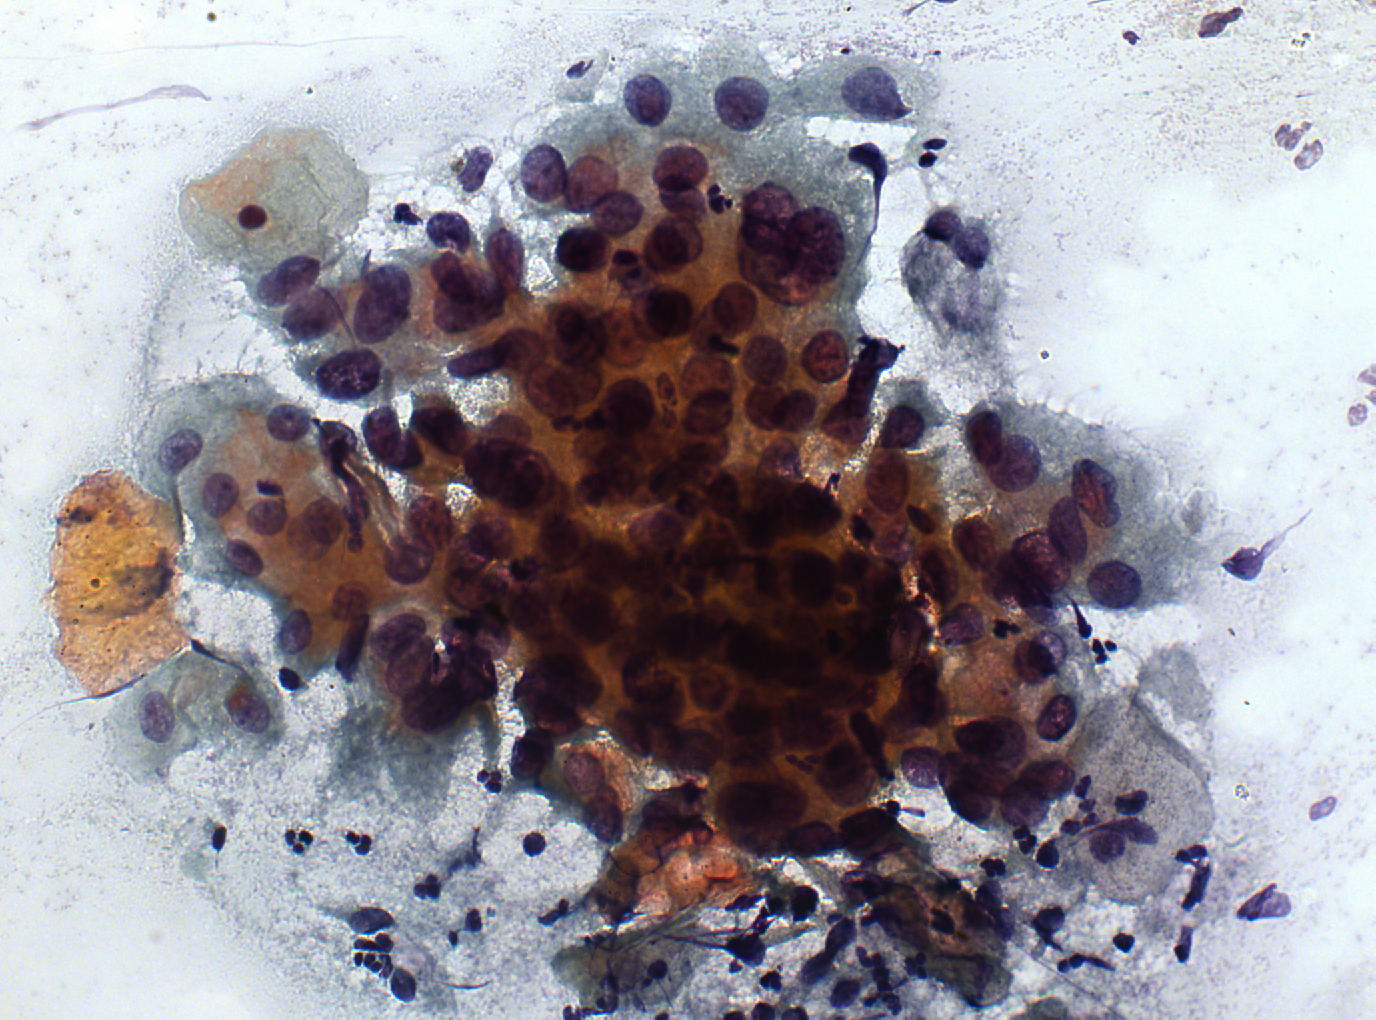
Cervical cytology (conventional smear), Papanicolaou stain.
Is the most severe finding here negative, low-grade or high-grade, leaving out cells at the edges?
High-grade (ASC-H or worse).
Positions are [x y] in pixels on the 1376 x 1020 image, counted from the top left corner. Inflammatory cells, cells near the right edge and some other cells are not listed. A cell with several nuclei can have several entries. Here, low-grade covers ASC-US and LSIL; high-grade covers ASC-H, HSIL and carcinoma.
High-grade (ASC-H or worse): [874 95]; [643 102]; [739 102]; [540 164]; [688 170]; [588 172]; [687 203]; [780 208]; [623 209]; [807 238]; [683 239]; [659 243]; [584 249]; [764 255]; [507 258]; [288 270]; [454 277]; [788 284]; [387 290]; [469 297]; [670 305]; [339 310]; [380 319]; [590 332]; [527 349]; [833 351]; [493 359]; [770 361]; [352 368]; [704 376]; [574 380]; [558 393]; [770 398]; [717 403]; [897 422]; [843 424]; [383 425]; [447 425]; [985 428]; [1017 459]; [624 471]; [897 478]; [517 483]; [1097 484]; [779 497]; [807 506]; [435 513]; [1077 533]; [655 535]; [980 537]; [569 538]; [903 540]; [492 545]; [720 547]; [625 556]; [417 557]; [1058 560]; [643 561]; [479 571]; [1013 574]; [952 579]; [815 582]; [1113 583]; [1039 589]; [395 623]; [970 623]; [495 630]; [1033 659]; [802 664]; [408 667]; [473 672]; [568 678]; [712 682]; [829 689]; [925 693]; [669 700]; [414 705]; [807 713]; [563 717]; [1059 719]; [629 729]; [1008 741]; [695 753]; [527 757]; [587 765]; [912 766]; [1059 776]; [852 777]; [990 780]; [792 796]; [975 799]; [749 801]; [1025 805]; [603 813]; [879 839]; [810 842]
Low-grade (ASC-US or LSIL): [292 425]; [188 448]; [223 483]; [260 520]; [324 520]; [304 530]; [252 558]; [337 597]; [297 628]; [245 708]; [167 713]
Negative (NILM): [249 213]; [945 217]; [975 245]; [1135 802]; [948 926]; [660 962]
Listed nuclei by grade: 96 high-grade, 11 low-grade and 6 NILM.